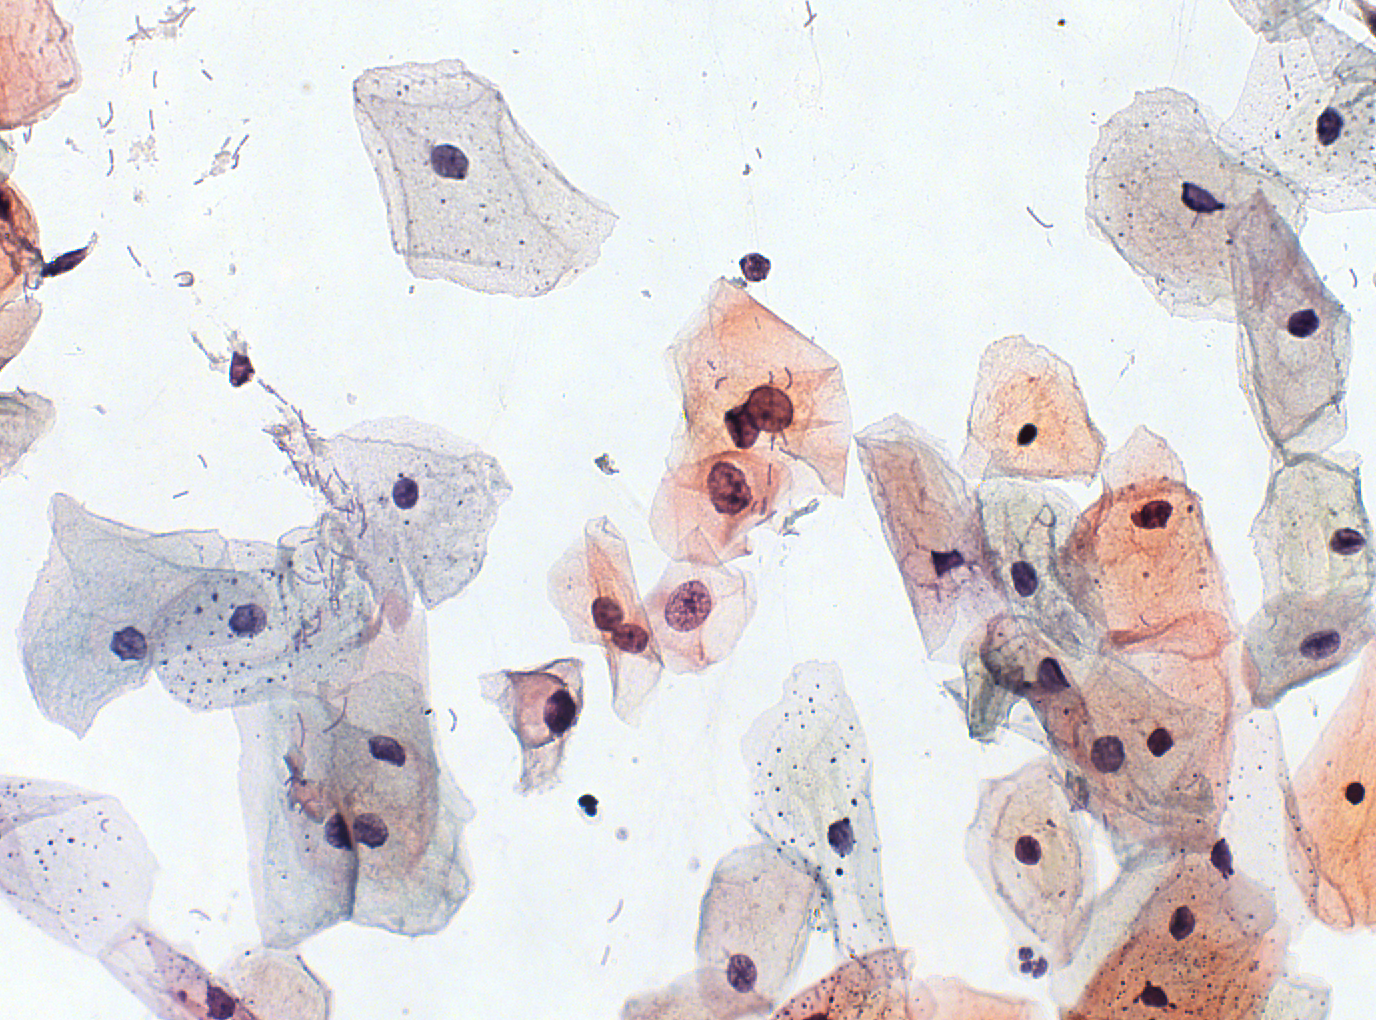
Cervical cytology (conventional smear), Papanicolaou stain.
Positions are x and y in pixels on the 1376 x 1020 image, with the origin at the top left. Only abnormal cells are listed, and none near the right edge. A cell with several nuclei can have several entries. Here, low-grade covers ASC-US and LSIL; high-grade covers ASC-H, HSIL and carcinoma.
Low-grade at x=768, y=410
Low-grade at x=744, y=427
Low-grade at x=730, y=487
Low-grade at x=693, y=600
Low-grade at x=608, y=614
Low-grade at x=630, y=636
Low-grade at x=563, y=707
Highest grade among these cells: low-grade (ASC-US or LSIL).